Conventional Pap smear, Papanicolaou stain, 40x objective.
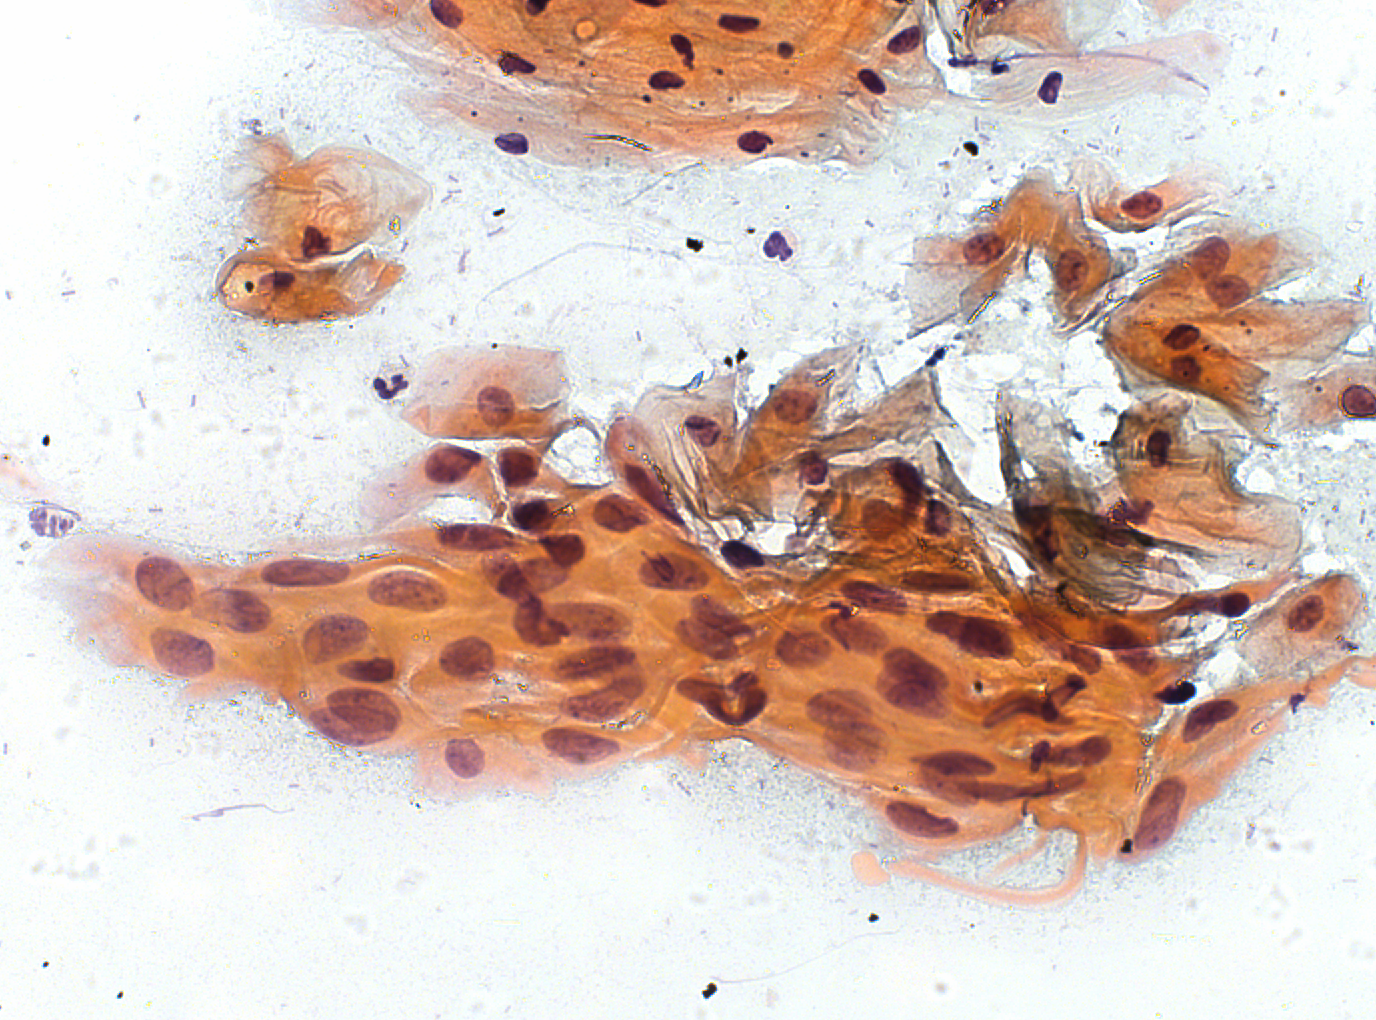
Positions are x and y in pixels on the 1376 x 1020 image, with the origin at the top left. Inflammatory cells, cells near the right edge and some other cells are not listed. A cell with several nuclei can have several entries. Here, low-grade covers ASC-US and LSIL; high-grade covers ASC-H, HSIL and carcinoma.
Atypical or low-grade squamous change (ASC-US or LSIL): x=453, y=459; x=523, y=464; x=653, y=486; x=623, y=507; x=885, y=518; x=569, y=534; x=479, y=535; x=317, y=559; x=550, y=565; x=678, y=567; x=510, y=574; x=154, y=576; x=945, y=581; x=410, y=592; x=870, y=595; x=250, y=601; x=717, y=605; x=530, y=612; x=593, y=620; x=952, y=622; x=339, y=636; x=989, y=636; x=869, y=638; x=718, y=641; x=830, y=645; x=465, y=650; x=1140, y=651; x=195, y=652; x=369, y=664; x=598, y=665; x=914, y=665; x=714, y=688; x=919, y=688; x=832, y=706; x=355, y=709; x=603, y=710; x=1008, y=710; x=1207, y=717; x=352, y=724; x=588, y=745; x=862, y=750; x=1079, y=751; x=953, y=756; x=1055, y=782; x=949, y=783; x=989, y=791; x=1162, y=813; x=922, y=822
Negative for intraepithelial lesion or malignancy (NILM): x=447, y=8; x=728, y=19; x=684, y=44; x=894, y=50; x=520, y=59; x=877, y=72; x=668, y=77; x=1047, y=83; x=764, y=139; x=514, y=143; x=1144, y=208; x=313, y=239; x=984, y=241; x=1215, y=244; x=1075, y=268; x=270, y=272; x=1220, y=278; x=1184, y=330; x=1188, y=358; x=493, y=404; x=793, y=409; x=702, y=430; x=1150, y=448; x=815, y=466; x=1229, y=603; x=472, y=759
Listed nuclei by grade: 48 low-grade and 26 NILM.
Highest grade among these cells: low-grade (ASC-US or LSIL).